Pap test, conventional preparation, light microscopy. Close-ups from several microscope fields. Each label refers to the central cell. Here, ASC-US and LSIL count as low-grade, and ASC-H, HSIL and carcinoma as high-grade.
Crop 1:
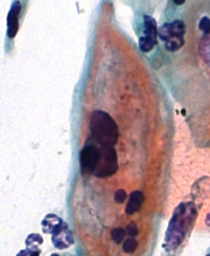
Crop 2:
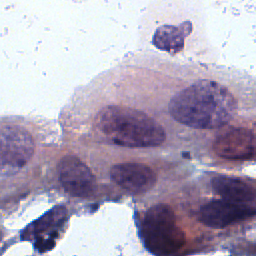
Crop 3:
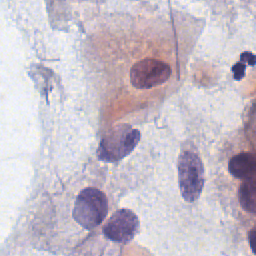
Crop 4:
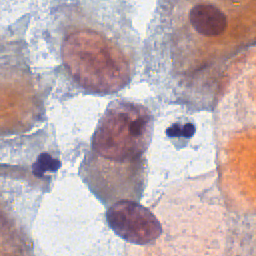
Crop 1: atypical or low-grade squamous change (ASC-US or LSIL)
Crop 2: atypical or low-grade squamous change (ASC-US or LSIL)
Crop 3: negative (NILM)
Crop 4: atypical or low-grade squamous change (ASC-US or LSIL)